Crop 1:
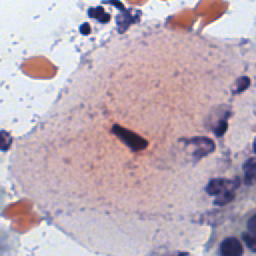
Cervical cytology (conventional smear), Papanicolaou stain.
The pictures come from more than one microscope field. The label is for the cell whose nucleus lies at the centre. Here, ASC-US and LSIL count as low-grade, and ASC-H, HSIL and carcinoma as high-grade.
NILM.
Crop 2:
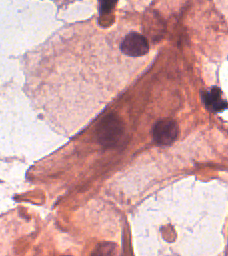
Classified as NILM.
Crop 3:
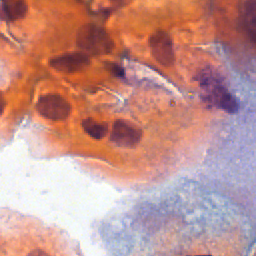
Read as NILM.